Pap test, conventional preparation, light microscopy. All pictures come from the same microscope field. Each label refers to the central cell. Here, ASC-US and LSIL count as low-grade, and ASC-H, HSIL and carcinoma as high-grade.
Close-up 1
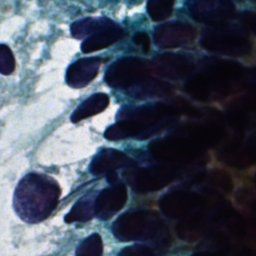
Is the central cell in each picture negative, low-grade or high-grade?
Seen here: high-grade (ASC-H or worse).
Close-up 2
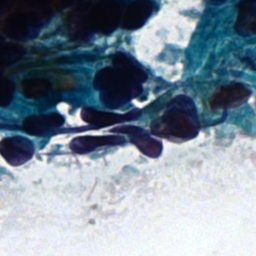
Interpretation: high-grade (ASC-H or worse).
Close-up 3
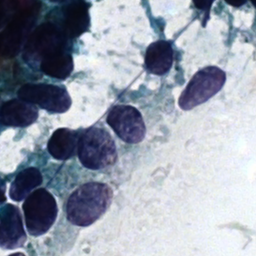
Read as high-grade (ASC-H or worse).
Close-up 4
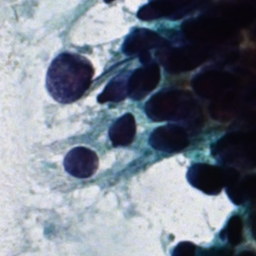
Seen here: high-grade (ASC-H or worse).
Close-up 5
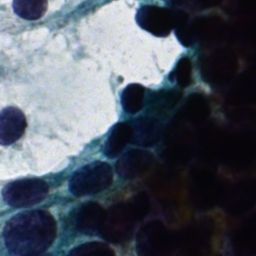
Classified as high-grade (ASC-H or worse).
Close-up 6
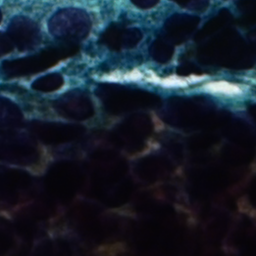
Interpretation: high-grade (ASC-H or worse).
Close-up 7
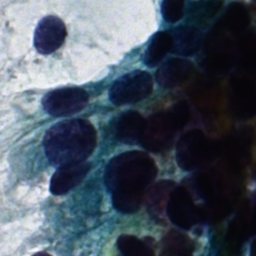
Classified as high-grade (ASC-H or worse).
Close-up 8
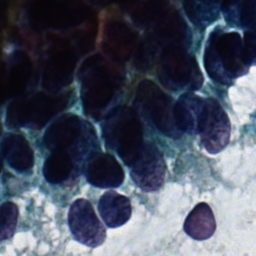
Read as high-grade (ASC-H or worse).